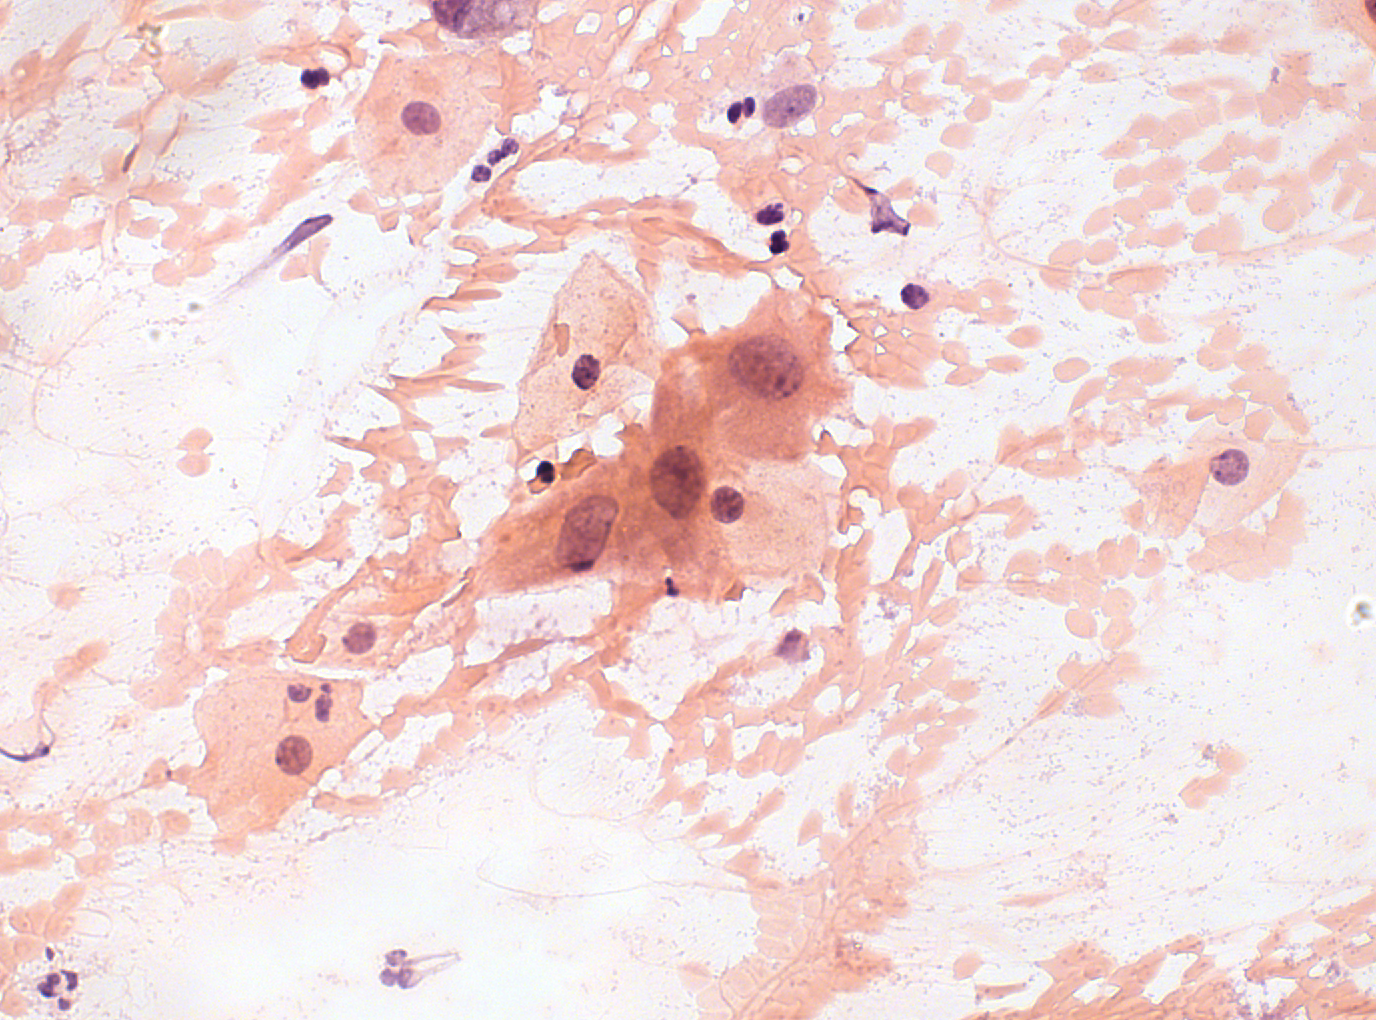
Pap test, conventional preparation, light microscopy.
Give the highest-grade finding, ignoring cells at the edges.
Low-grade range, ASC-US to LSIL.
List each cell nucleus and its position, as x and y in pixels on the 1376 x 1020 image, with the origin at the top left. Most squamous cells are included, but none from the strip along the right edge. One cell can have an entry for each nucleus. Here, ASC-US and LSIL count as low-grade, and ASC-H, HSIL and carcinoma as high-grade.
- x=788, y=104: NILM
- x=424, y=116: NILM
- x=763, y=363: low-grade
- x=586, y=374: NILM
- x=1226, y=467: NILM
- x=682, y=483: low-grade
- x=728, y=507: NILM
- x=587, y=534: low-grade
- x=366, y=639: NILM
- x=295, y=746: NILM